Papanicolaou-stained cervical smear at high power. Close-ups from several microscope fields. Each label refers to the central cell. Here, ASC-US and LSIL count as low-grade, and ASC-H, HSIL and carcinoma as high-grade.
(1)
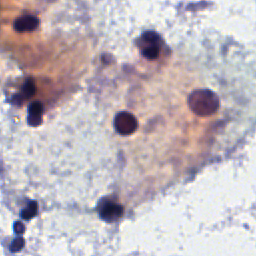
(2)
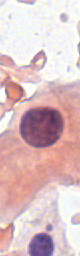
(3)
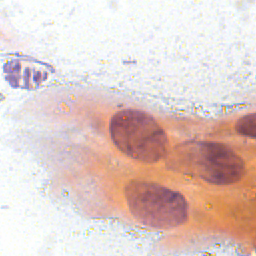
Image 1: NILM
Image 2: low-grade (ASC-US or LSIL)
Image 3: low-grade (ASC-US or LSIL)